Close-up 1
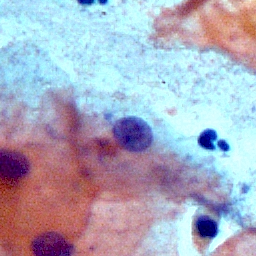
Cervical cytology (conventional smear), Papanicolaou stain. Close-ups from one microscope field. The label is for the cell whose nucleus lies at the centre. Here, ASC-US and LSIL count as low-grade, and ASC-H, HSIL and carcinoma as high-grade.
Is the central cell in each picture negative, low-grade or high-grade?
Classified as negative for intraepithelial lesion or malignancy (NILM).
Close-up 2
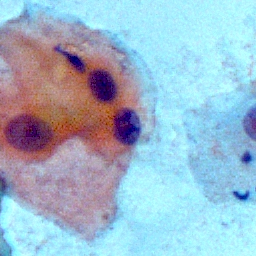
Read as negative for intraepithelial lesion or malignancy (NILM).
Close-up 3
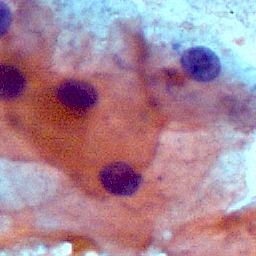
Negative for intraepithelial lesion or malignancy (NILM).